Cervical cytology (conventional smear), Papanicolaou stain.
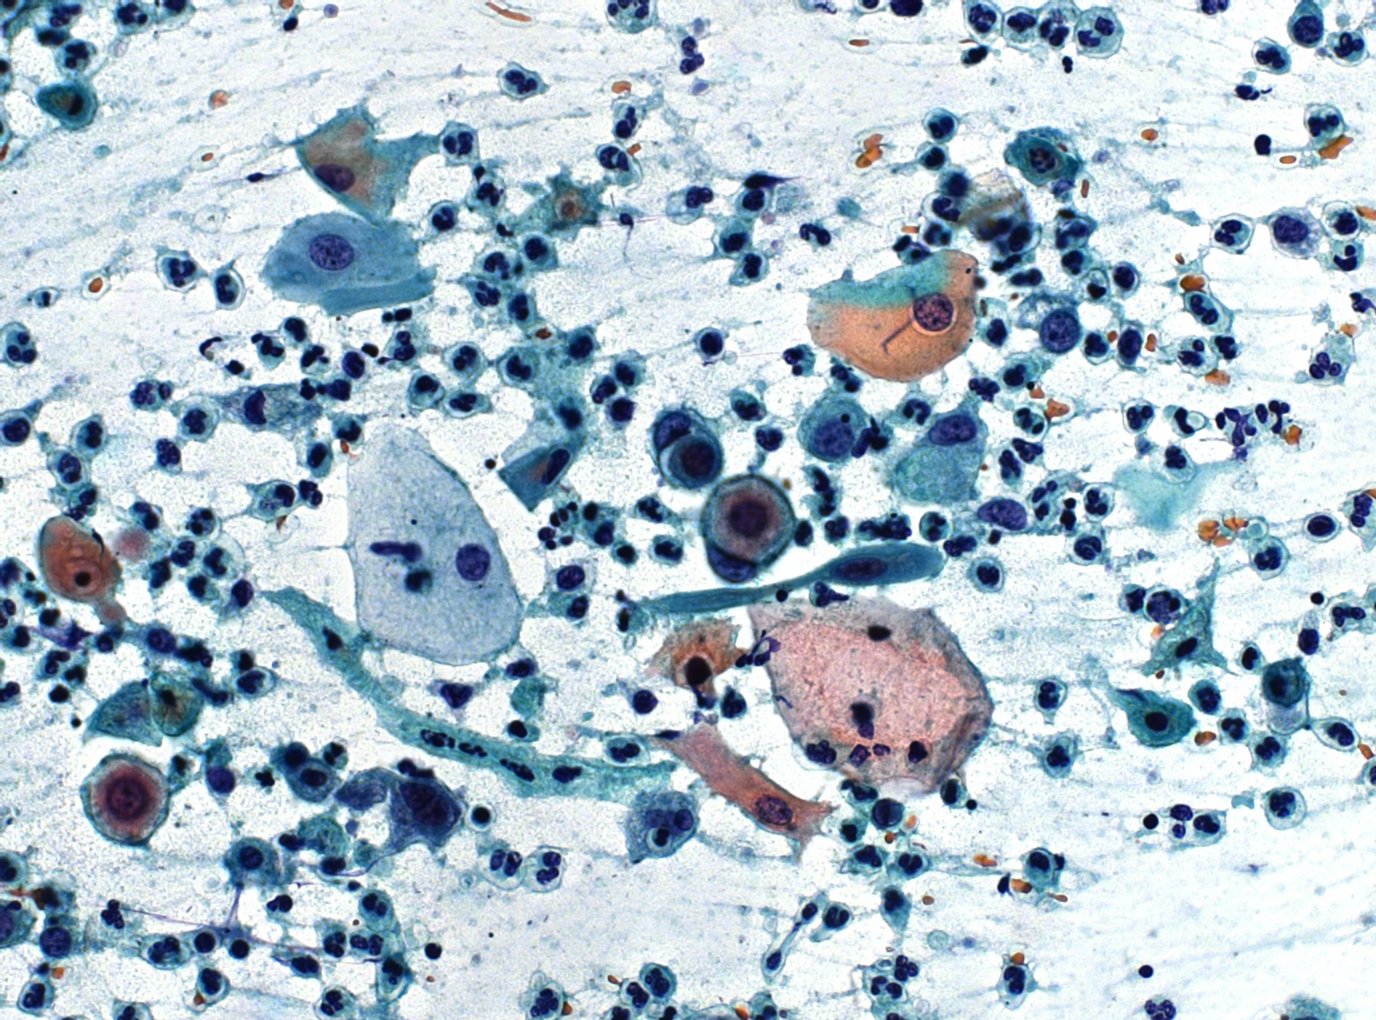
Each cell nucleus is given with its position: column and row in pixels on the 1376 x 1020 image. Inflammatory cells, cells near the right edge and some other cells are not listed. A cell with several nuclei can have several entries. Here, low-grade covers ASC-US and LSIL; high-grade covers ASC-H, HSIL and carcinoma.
High-grade: column 1063, row 329; column 829, row 433; column 689, row 450; column 1006, row 509; column 748, row 516; column 732, row 559; column 858, row 565; column 421, row 789; column 129, row 799; column 439, row 812
Atypical or low-grade squamous change (ASC-US or LSIL): column 336, row 176; column 329, row 249; column 934, row 309; column 953, row 427; column 474, row 558; column 694, row 668; column 774, row 806
Negative for intraepithelial lesion or malignancy (NILM): column 1188, row 646; column 1162, row 718
Listed nuclei by grade: 10 high-grade, 7 low-grade and 2 NILM.
Highest grade among these cells: high-grade (ASC-H or worse).